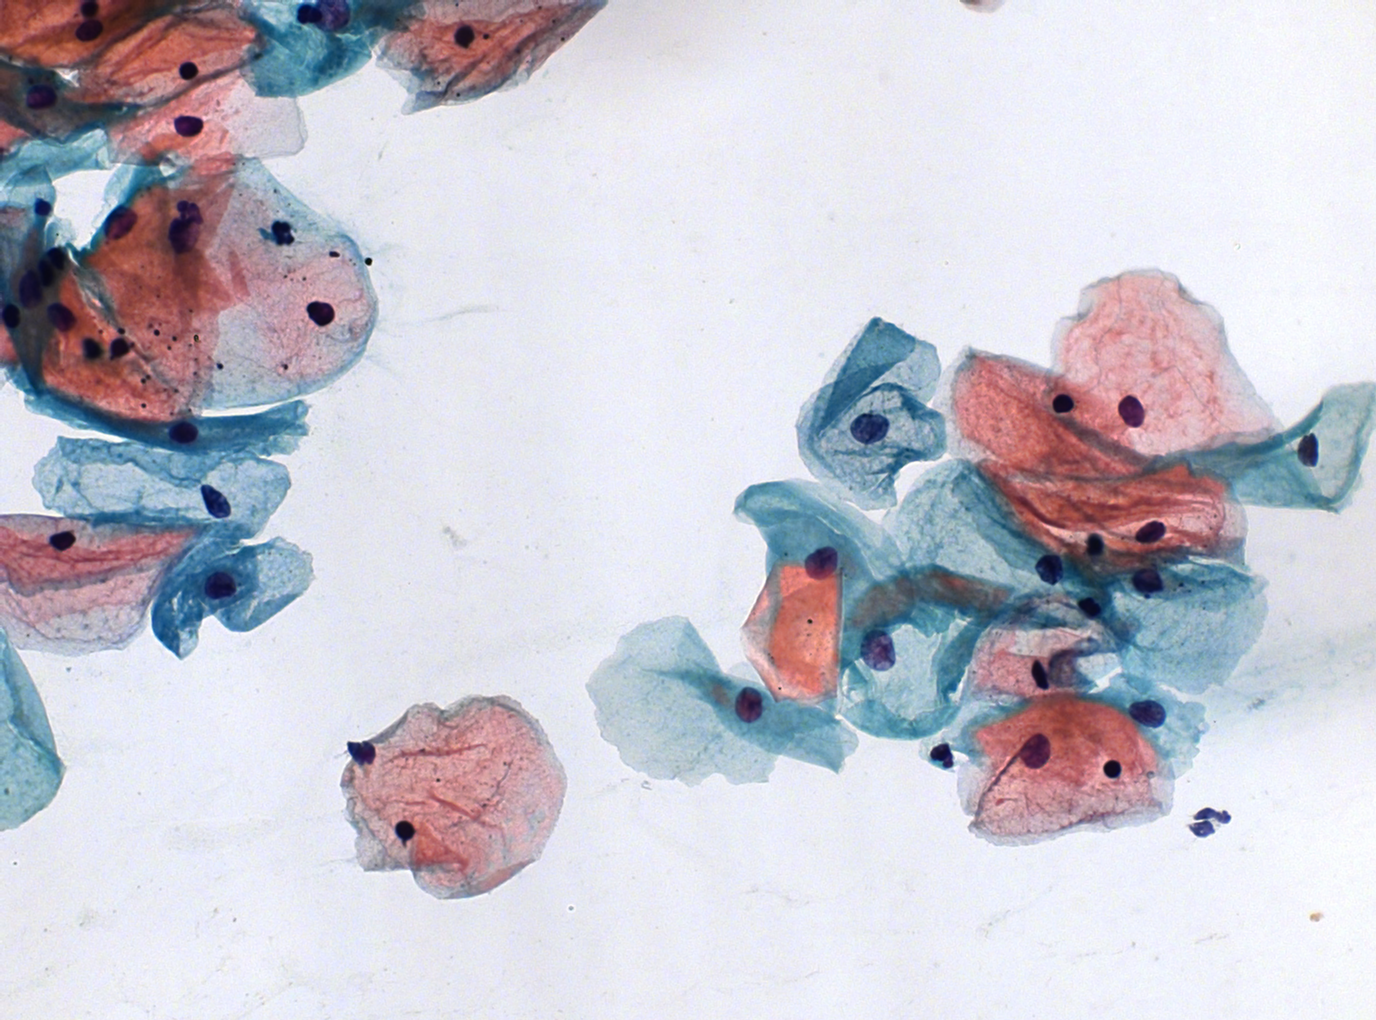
Cervical cytology (conventional smear), Papanicolaou stain.
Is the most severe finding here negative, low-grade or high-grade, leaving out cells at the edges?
Negative for intraepithelial lesion or malignancy (NILM).
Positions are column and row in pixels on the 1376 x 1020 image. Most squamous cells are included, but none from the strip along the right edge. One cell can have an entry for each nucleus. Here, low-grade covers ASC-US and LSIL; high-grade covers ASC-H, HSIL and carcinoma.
NILM at column 331, row 12
NILM at column 90, row 29
NILM at column 467, row 33
NILM at column 188, row 69
NILM at column 42, row 91
NILM at column 190, row 121
NILM at column 122, row 220
NILM at column 185, row 235
NILM at column 29, row 285
NILM at column 323, row 312
NILM at column 62, row 313
NILM at column 12, row 314
NILM at column 120, row 346
NILM at column 1065, row 401
NILM at column 1131, row 408
NILM at column 872, row 424
NILM at column 185, row 428
NILM at column 217, row 501
NILM at column 1155, row 529
NILM at column 62, row 537
NILM at column 1099, row 542
NILM at column 823, row 559
NILM at column 1052, row 565
NILM at column 1149, row 578
NILM at column 221, row 582
NILM at column 880, row 649
NILM at column 1041, row 674
NILM at column 749, row 704
NILM at column 1148, row 711
NILM at column 1036, row 747
NILM at column 1114, row 768
NILM at column 406, row 828
Listed nuclei by grade: 32 NILM.